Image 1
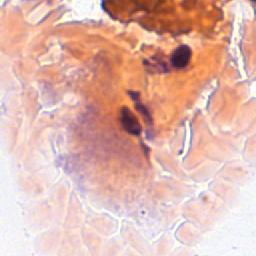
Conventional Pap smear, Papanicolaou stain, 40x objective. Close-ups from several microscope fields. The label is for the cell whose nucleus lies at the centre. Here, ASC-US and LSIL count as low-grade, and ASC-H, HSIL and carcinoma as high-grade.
Negative (NILM).
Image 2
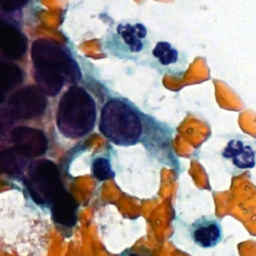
Classified as high-grade.
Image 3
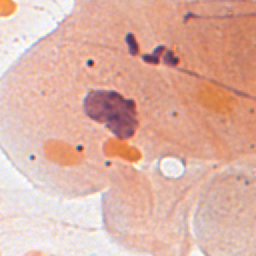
Read as low-grade range, ASC-US to LSIL.
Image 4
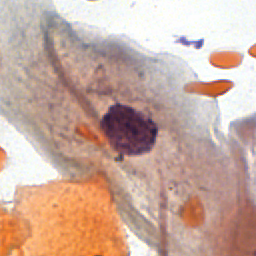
Read as low-grade range, ASC-US to LSIL.
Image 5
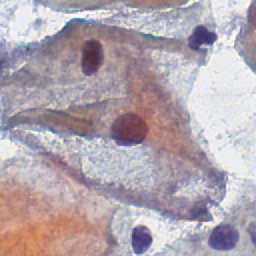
Negative (NILM).